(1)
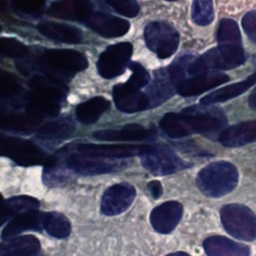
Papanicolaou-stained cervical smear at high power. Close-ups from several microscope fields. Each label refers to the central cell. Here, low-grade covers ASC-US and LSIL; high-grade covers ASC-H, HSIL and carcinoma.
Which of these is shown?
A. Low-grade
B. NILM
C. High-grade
C. High-grade
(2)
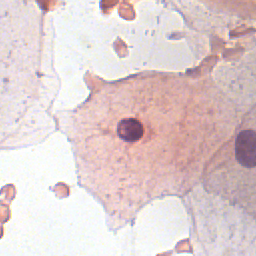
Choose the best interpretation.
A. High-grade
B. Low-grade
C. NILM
C. NILM
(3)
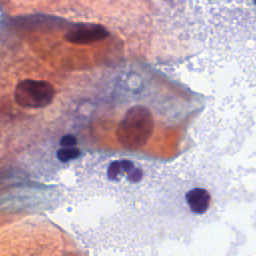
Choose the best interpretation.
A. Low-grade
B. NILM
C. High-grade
B. NILM